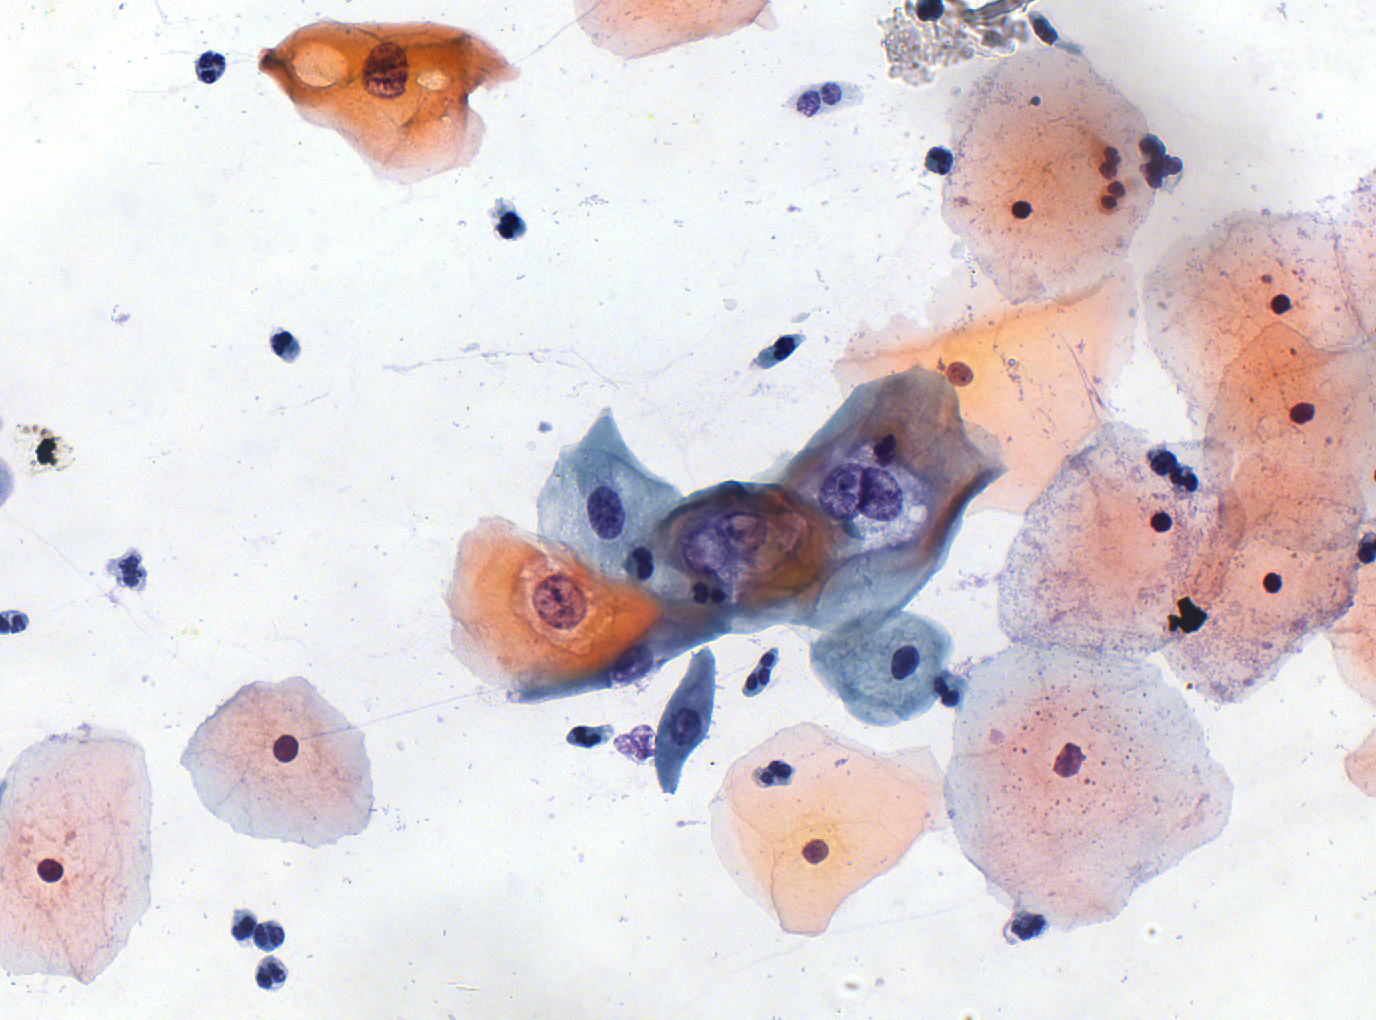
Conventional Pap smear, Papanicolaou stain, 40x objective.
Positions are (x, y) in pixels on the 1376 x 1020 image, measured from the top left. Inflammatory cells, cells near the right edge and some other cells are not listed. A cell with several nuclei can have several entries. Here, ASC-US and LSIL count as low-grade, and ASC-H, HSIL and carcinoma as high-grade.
- (394, 69): low-grade
- (1028, 209): NILM
- (963, 373): NILM
- (852, 487): low-grade
- (870, 495): low-grade
- (600, 509): low-grade
- (1165, 522): NILM
- (752, 539): low-grade
- (709, 551): low-grade
- (1272, 581): NILM
- (564, 591): low-grade
- (628, 656): NILM
- (910, 666): NILM
- (684, 719): NILM
- (298, 735): NILM
- (1082, 760): NILM
- (818, 831): NILM
- (53, 862): NILM
Highest grade among these cells: atypical or low-grade squamous change (ASC-US or LSIL).